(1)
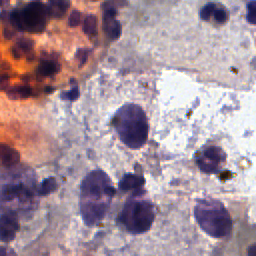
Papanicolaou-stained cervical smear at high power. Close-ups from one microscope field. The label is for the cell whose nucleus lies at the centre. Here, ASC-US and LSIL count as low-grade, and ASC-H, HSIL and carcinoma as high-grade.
Interpretation: NILM.
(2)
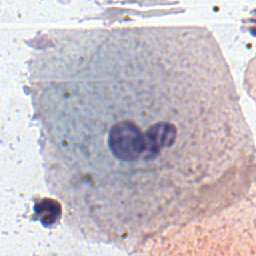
Read as NILM.
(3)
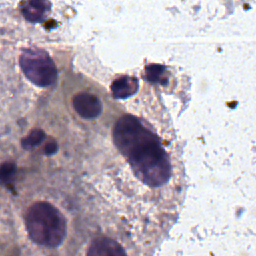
Classified as low-grade (ASC-US or LSIL).